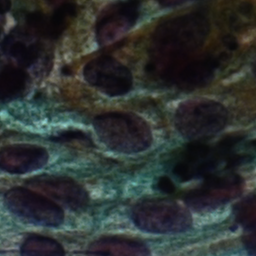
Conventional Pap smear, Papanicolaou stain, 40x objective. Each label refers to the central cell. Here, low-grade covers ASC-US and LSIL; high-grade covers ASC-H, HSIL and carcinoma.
Classified as high-grade (ASC-H or worse).